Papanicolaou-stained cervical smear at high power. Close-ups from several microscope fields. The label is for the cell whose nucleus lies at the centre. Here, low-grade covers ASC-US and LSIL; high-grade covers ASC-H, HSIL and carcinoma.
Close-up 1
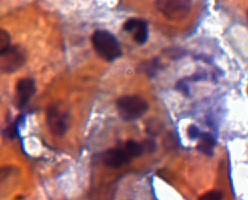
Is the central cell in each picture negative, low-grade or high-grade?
Interpretation: NILM.
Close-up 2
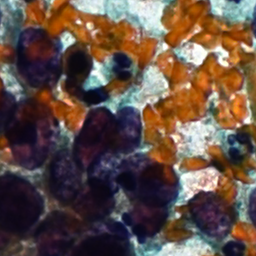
Classified as high-grade squamous abnormality (ASC-H, HSIL or carcinoma).
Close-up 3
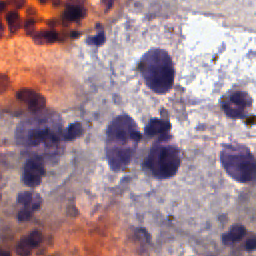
Seen here: NILM.
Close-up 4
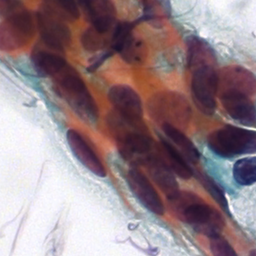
Seen here: high-grade squamous abnormality (ASC-H, HSIL or carcinoma).
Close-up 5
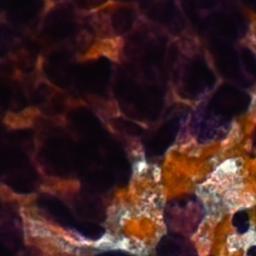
Read as high-grade squamous abnormality (ASC-H, HSIL or carcinoma).